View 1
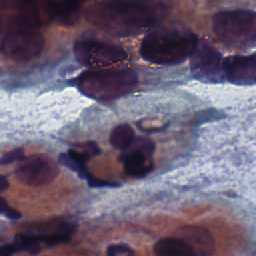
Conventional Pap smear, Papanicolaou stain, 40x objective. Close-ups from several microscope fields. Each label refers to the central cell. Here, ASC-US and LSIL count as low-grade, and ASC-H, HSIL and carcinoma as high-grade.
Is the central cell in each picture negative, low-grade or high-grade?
Seen here: negative (NILM).
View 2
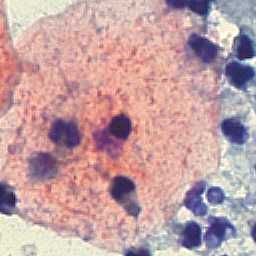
Classified as negative (NILM).